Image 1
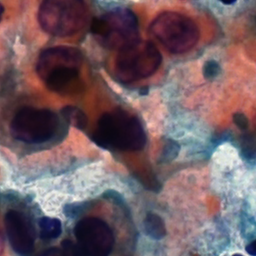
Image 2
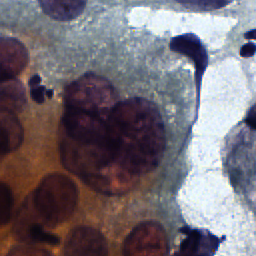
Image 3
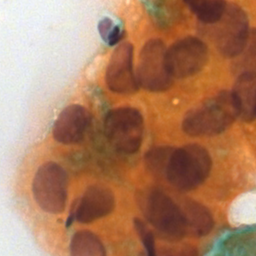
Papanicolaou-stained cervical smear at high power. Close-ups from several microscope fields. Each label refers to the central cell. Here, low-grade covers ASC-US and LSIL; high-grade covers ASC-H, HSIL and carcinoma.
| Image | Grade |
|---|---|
| 1 | high-grade range, ASC-H to squamous cell carcinoma |
| 2 | high-grade range, ASC-H to squamous cell carcinoma |
| 3 | high-grade range, ASC-H to squamous cell carcinoma |